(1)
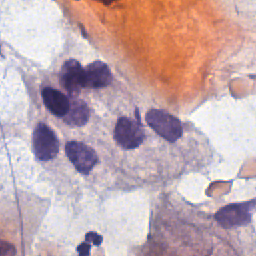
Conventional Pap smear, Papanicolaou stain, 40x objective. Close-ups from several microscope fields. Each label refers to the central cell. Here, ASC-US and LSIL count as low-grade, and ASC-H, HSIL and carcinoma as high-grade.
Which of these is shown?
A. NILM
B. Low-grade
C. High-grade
A. NILM
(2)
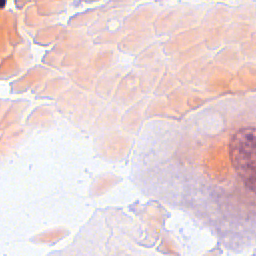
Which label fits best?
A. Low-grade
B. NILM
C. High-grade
B. NILM
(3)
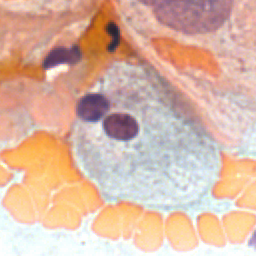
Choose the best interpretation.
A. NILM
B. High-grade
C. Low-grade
A. NILM